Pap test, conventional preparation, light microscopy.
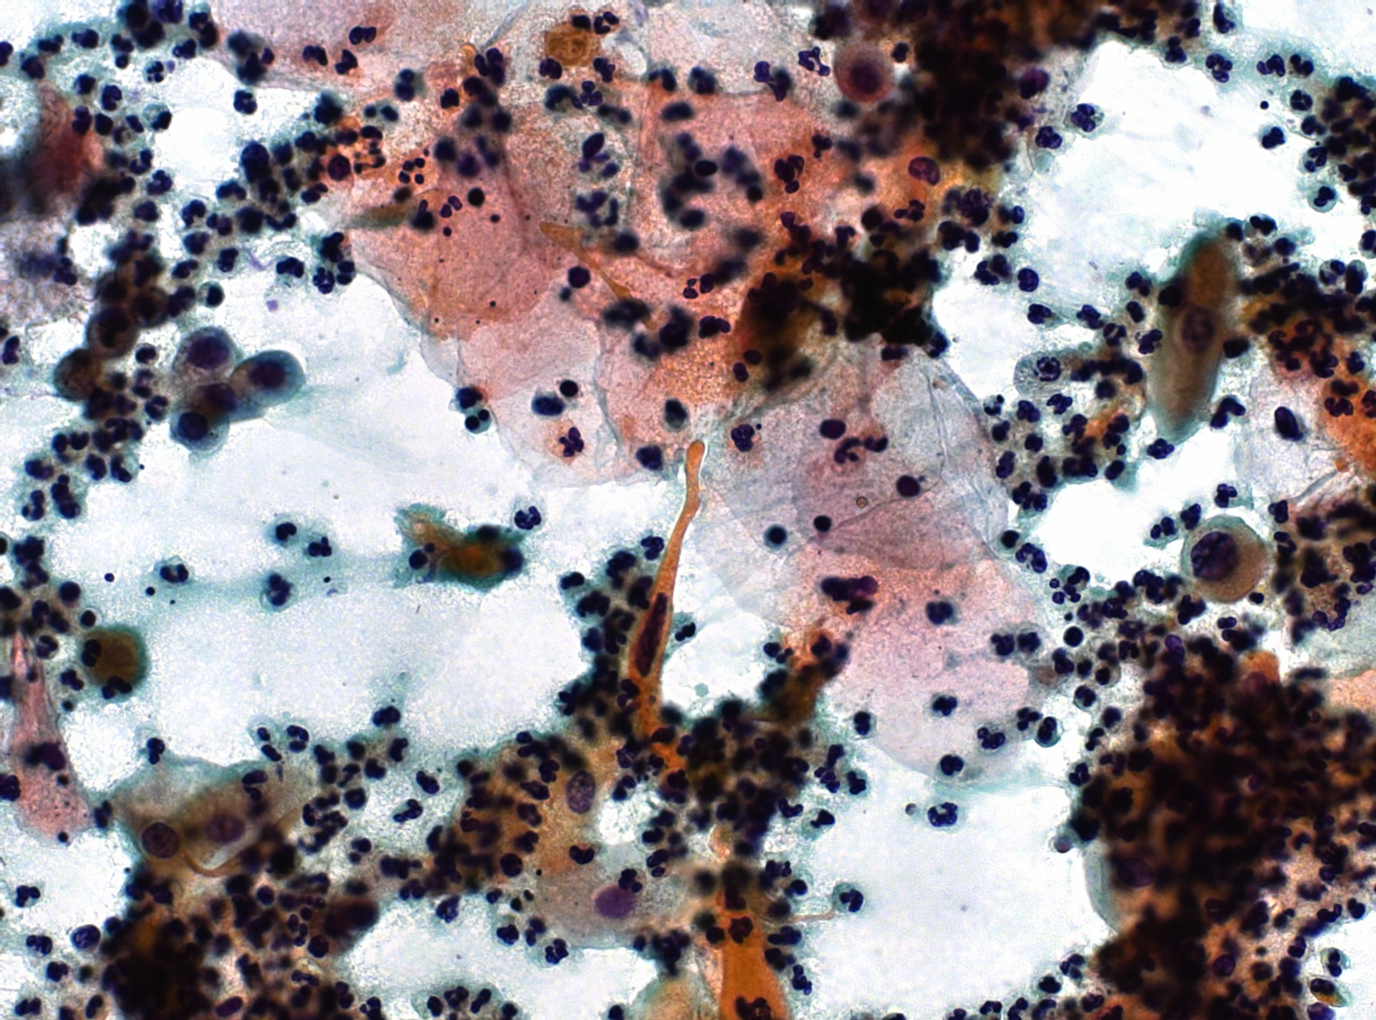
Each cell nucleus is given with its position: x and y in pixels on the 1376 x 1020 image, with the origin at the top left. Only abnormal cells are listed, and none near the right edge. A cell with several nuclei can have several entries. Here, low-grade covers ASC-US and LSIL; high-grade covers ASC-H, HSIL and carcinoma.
High-grade (ASC-H or worse): x=110, y=321; x=210, y=347; x=273, y=373; x=224, y=395; x=193, y=425; x=1217, y=555; x=652, y=641
Atypical or low-grade squamous change (ASC-US or LSIL): x=929, y=170; x=1208, y=330; x=581, y=789; x=232, y=828; x=157, y=841; x=619, y=902
Highest grade among these cells: high-grade range, ASC-H to squamous cell carcinoma.